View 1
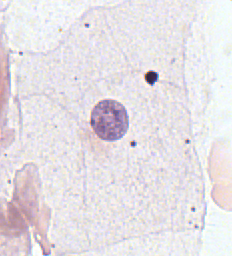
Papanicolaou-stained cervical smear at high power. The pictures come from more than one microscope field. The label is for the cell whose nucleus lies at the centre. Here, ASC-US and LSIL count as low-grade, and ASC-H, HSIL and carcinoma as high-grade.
Grade: NILM
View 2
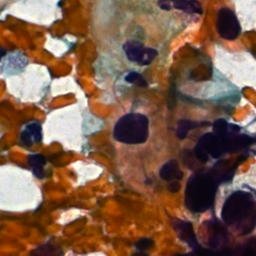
Grade: low-grade range, ASC-US to LSIL